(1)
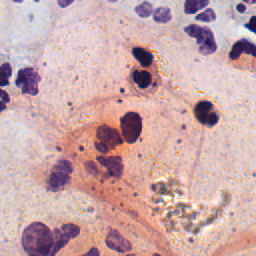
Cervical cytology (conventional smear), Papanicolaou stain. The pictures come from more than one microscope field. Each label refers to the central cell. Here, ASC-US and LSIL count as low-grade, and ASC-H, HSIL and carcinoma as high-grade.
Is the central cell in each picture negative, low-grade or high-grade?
Classified as negative for intraepithelial lesion or malignancy (NILM).
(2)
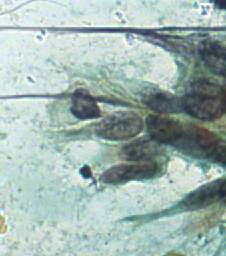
High-grade (ASC-H or worse).